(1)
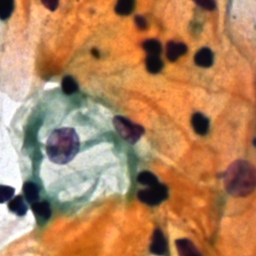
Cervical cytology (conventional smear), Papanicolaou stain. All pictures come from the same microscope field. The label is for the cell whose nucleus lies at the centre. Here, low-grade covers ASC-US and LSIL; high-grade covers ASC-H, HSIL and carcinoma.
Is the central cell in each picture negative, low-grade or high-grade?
NILM.
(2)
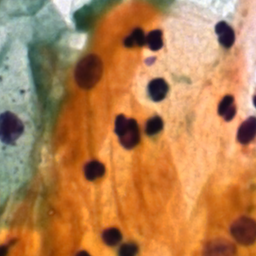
Interpretation: NILM.
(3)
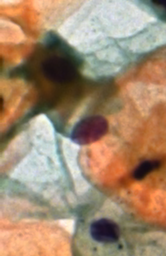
Read as NILM.
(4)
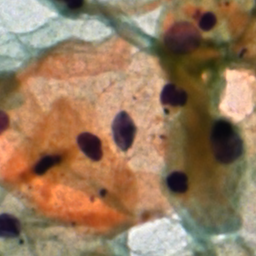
Seen here: NILM.
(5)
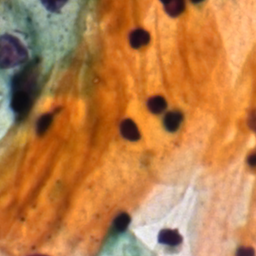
Interpretation: NILM.